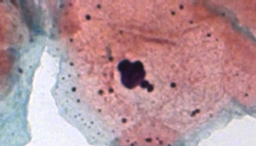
Cervical cytology (conventional smear), Papanicolaou stain.
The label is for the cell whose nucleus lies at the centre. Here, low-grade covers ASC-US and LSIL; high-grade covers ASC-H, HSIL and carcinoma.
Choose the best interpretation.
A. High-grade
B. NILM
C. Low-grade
B. NILM